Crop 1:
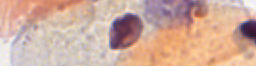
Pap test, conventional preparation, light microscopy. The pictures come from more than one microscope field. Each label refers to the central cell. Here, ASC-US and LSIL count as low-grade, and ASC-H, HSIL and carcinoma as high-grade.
Negative for intraepithelial lesion or malignancy (NILM).
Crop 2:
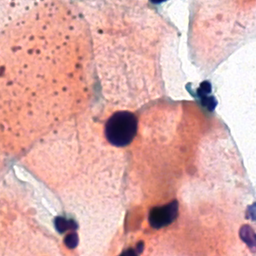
Negative for intraepithelial lesion or malignancy (NILM).
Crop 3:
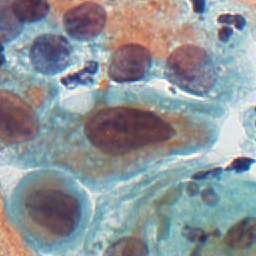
Read as high-grade.
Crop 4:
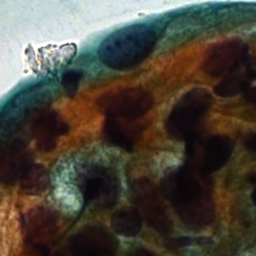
Interpretation: high-grade.
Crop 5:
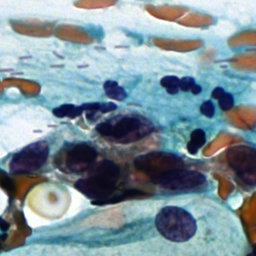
High-grade.